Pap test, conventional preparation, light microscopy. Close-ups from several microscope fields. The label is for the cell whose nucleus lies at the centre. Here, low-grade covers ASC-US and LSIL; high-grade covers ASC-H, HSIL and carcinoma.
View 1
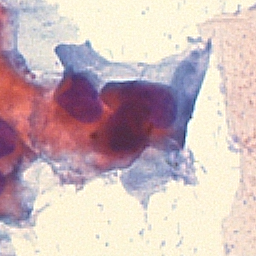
Read as low-grade.
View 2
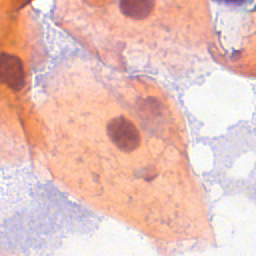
Negative for intraepithelial lesion or malignancy (NILM).
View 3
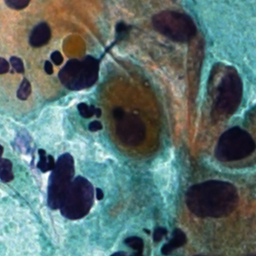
Negative for intraepithelial lesion or malignancy (NILM).